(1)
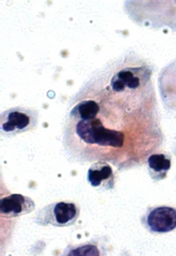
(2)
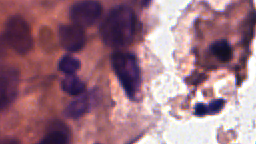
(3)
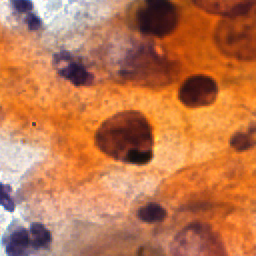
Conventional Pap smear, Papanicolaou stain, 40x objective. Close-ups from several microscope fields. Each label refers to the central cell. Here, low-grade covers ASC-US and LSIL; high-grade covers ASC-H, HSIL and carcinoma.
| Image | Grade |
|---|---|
| 1 | NILM |
| 2 | atypical or low-grade squamous change (ASC-US or LSIL) |
| 3 | atypical or low-grade squamous change (ASC-US or LSIL) |